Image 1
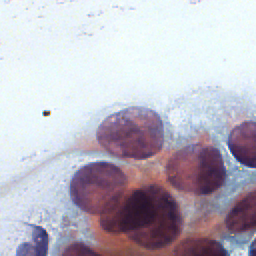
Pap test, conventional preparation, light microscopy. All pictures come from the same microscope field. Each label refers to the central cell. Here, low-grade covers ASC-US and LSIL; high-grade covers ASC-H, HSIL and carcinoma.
Grade: high-grade range, ASC-H to squamous cell carcinoma
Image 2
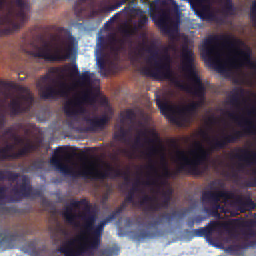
Grade: high-grade range, ASC-H to squamous cell carcinoma
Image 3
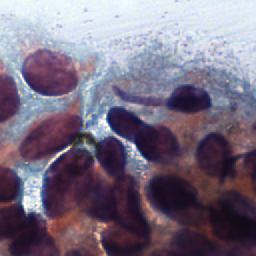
Grade: high-grade range, ASC-H to squamous cell carcinoma
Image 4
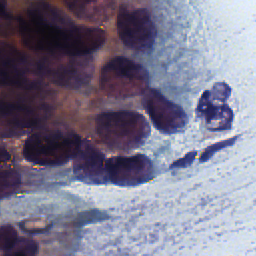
Grade: high-grade range, ASC-H to squamous cell carcinoma
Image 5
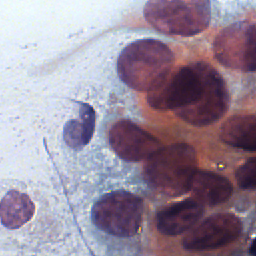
Grade: high-grade range, ASC-H to squamous cell carcinoma